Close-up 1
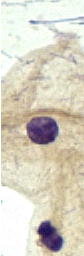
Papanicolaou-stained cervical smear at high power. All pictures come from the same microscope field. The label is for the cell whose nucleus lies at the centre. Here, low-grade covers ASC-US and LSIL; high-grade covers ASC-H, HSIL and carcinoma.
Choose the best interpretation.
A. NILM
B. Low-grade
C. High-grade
A. NILM
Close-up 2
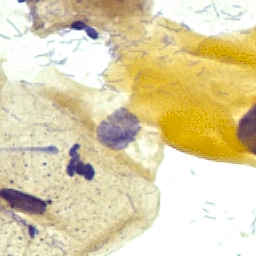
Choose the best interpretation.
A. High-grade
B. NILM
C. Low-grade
B. NILM